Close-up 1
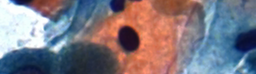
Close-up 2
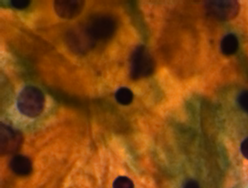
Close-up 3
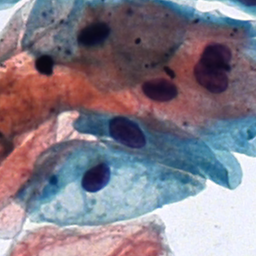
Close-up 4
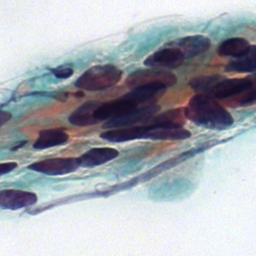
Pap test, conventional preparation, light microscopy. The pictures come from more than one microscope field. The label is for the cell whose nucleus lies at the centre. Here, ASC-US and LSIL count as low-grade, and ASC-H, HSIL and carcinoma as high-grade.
Close-up 1: NILM
Close-up 2: NILM
Close-up 3: NILM
Close-up 4: high-grade range, ASC-H to squamous cell carcinoma